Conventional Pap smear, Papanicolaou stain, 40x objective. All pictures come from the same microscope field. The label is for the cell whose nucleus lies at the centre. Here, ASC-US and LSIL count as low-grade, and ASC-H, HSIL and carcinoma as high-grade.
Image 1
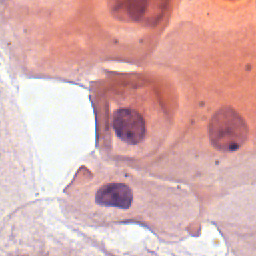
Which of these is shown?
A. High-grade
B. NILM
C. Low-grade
C. Low-grade
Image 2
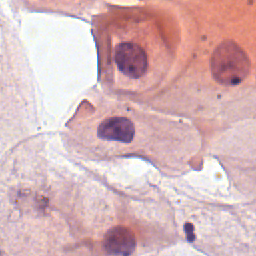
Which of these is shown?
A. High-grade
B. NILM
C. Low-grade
B. NILM